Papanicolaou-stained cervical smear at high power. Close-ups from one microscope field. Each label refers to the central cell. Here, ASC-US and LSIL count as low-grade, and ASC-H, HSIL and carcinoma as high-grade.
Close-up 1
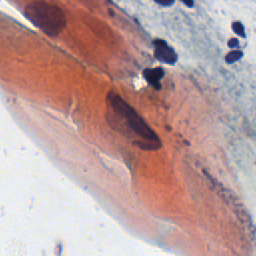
Grade: low-grade
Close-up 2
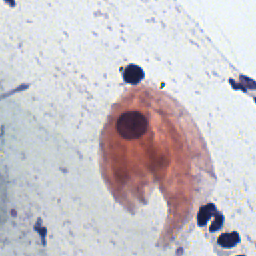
Grade: NILM
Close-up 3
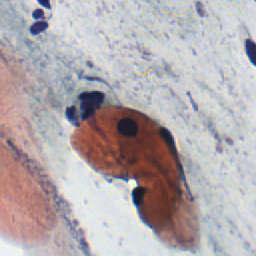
Grade: NILM